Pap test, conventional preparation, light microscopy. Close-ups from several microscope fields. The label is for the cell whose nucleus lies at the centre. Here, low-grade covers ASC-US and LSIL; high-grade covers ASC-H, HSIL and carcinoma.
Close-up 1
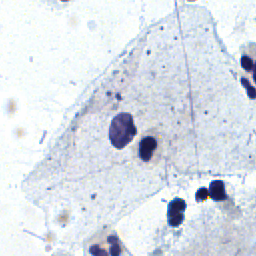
Read as NILM.
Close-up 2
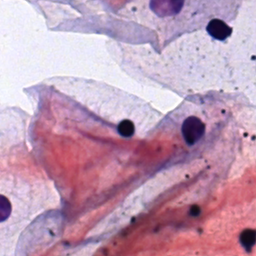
Interpretation: NILM.
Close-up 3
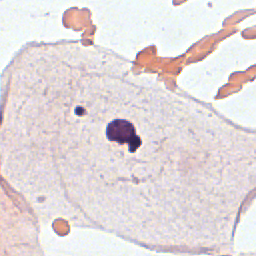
Read as NILM.
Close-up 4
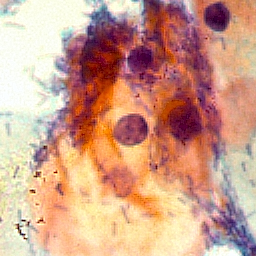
Seen here: NILM.
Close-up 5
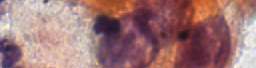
Read as low-grade.
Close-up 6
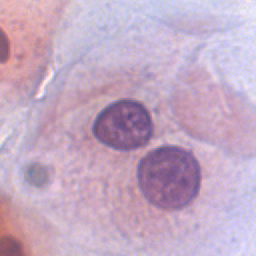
Interpretation: low-grade.